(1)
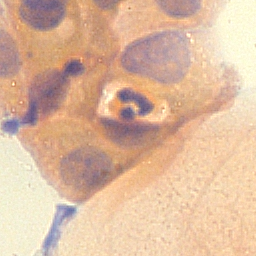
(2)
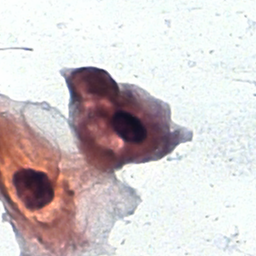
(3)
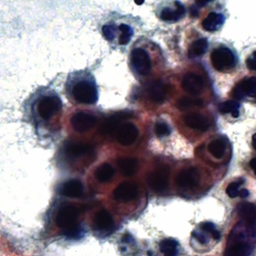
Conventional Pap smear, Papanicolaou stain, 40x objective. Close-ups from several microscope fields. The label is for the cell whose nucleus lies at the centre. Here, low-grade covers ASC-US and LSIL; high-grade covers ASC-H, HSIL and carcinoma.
{"image_1": "low-grade", "image_2": "low-grade", "image_3": "high-grade"}